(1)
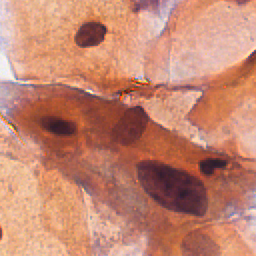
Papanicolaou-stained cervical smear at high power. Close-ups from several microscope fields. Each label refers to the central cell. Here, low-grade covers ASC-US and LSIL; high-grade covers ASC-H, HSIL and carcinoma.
Read as NILM.
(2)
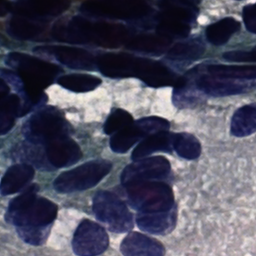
Classified as high-grade squamous abnormality (ASC-H, HSIL or carcinoma).